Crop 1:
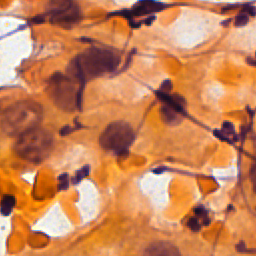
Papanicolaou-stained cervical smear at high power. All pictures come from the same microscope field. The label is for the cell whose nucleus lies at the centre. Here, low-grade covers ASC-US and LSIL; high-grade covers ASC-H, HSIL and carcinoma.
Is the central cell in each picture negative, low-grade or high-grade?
Classified as negative (NILM).
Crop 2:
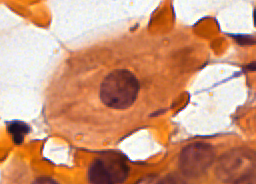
Seen here: negative (NILM).
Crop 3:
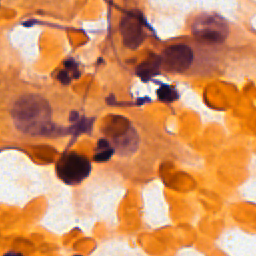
Seen here: negative (NILM).
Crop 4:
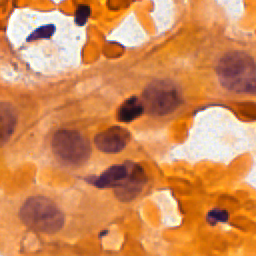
Read as negative (NILM).
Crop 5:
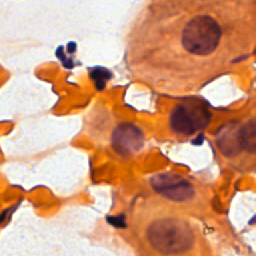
Negative (NILM).
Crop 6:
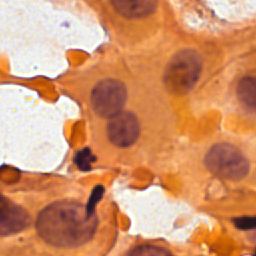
Interpretation: negative (NILM).
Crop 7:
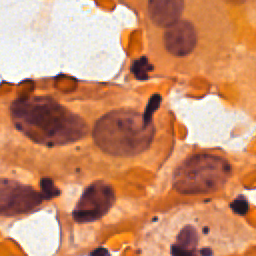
Interpretation: low-grade range, ASC-US to LSIL.
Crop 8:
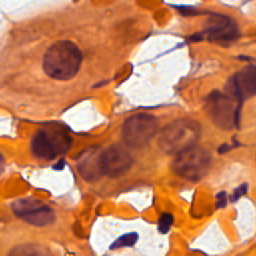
Seen here: negative (NILM).